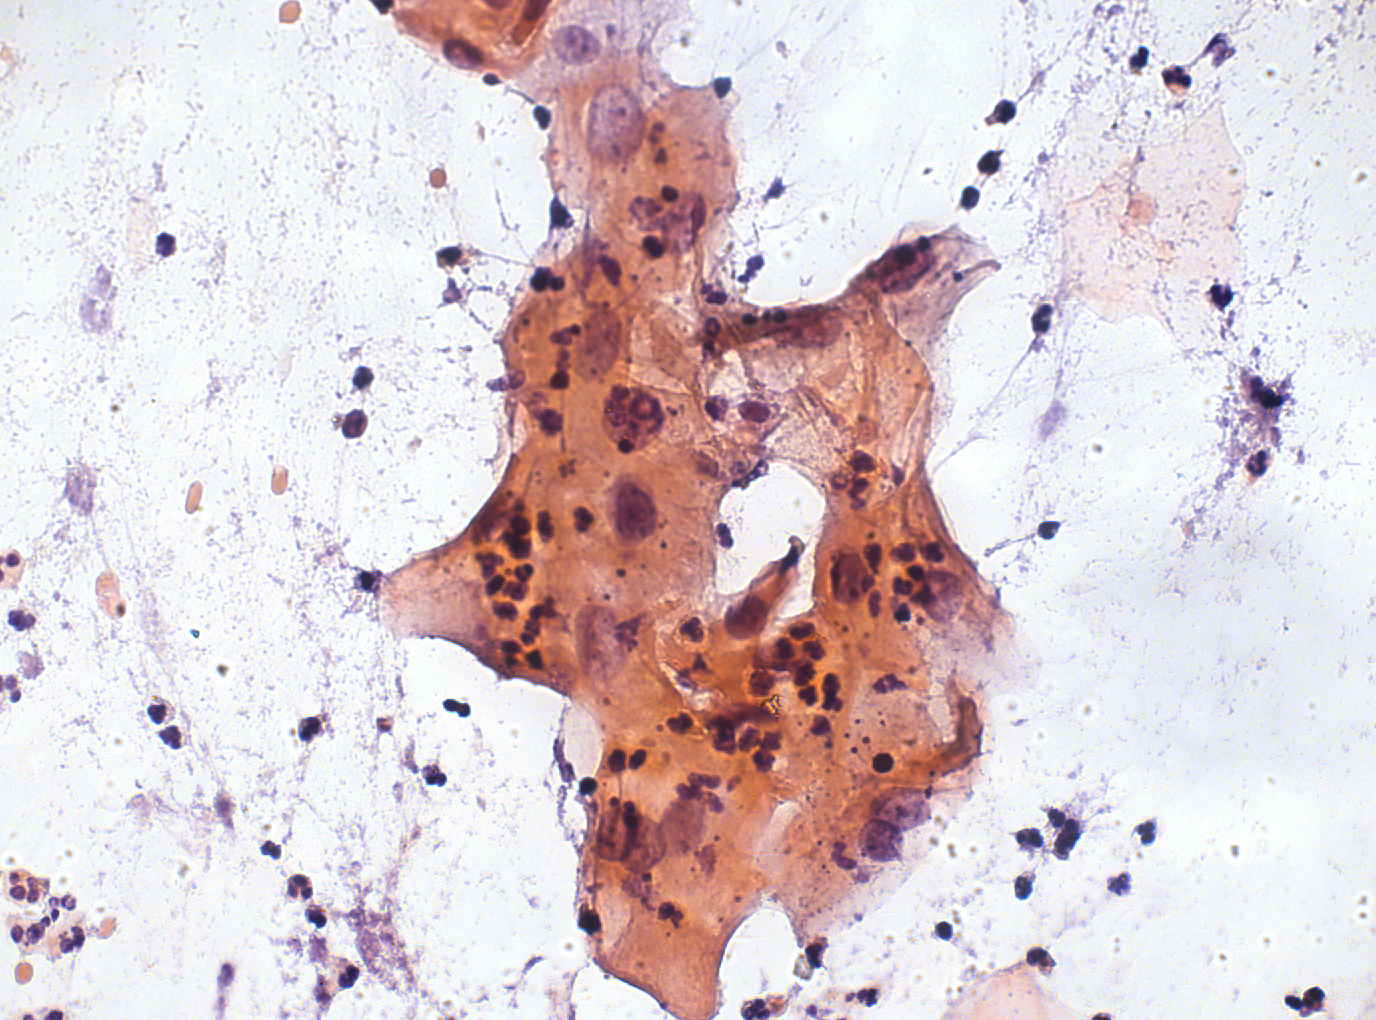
Cervical cytology (conventional smear), Papanicolaou stain.
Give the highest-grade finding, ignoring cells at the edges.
Low-grade (ASC-US or LSIL).
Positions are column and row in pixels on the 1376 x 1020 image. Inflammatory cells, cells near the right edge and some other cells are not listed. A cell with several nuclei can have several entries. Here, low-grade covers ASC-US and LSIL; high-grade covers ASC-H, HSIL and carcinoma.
Low-grade at column 576, row 43
Low-grade at column 460, row 54
Low-grade at column 622, row 136
Low-grade at column 690, row 228
Low-grade at column 910, row 270
Low-grade at column 812, row 330
Low-grade at column 598, row 339
Low-grade at column 636, row 404
Low-grade at column 636, row 504
Low-grade at column 852, row 583
Low-grade at column 942, row 596
Low-grade at column 744, row 619
Low-grade at column 599, row 640
Low-grade at column 904, row 808
Low-grade at column 680, row 825
Low-grade at column 619, row 827
Low-grade at column 882, row 840
Low-grade at column 646, row 847
Listed nuclei by grade: 18 low-grade.